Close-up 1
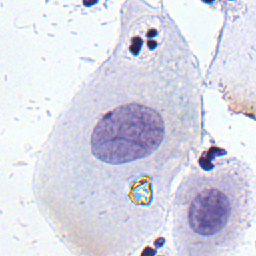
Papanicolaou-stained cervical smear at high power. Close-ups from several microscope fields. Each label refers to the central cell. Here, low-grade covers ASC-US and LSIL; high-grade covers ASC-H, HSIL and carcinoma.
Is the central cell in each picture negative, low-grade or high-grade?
Interpretation: atypical or low-grade squamous change (ASC-US or LSIL).
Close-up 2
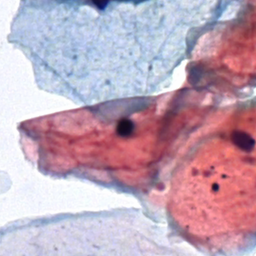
NILM.
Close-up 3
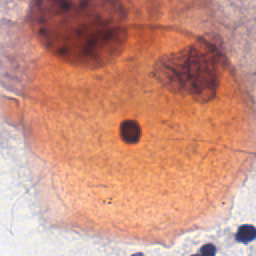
Interpretation: NILM.
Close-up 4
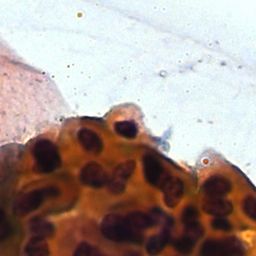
Read as atypical or low-grade squamous change (ASC-US or LSIL).